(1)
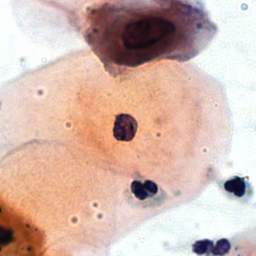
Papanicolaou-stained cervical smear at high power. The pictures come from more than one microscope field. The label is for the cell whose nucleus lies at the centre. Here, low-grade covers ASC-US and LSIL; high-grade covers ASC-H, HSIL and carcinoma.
Grade: negative (NILM)
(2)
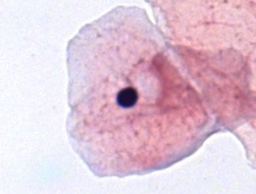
Grade: negative (NILM)
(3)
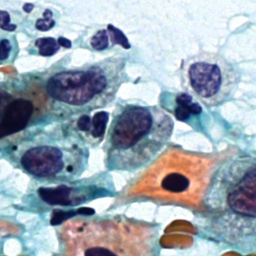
Grade: high-grade (ASC-H or worse)
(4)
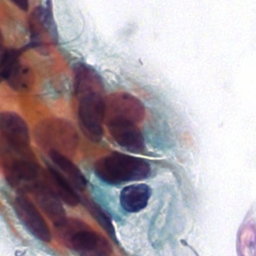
Grade: high-grade (ASC-H or worse)
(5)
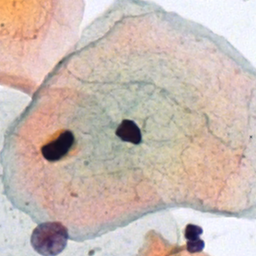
Grade: negative (NILM)